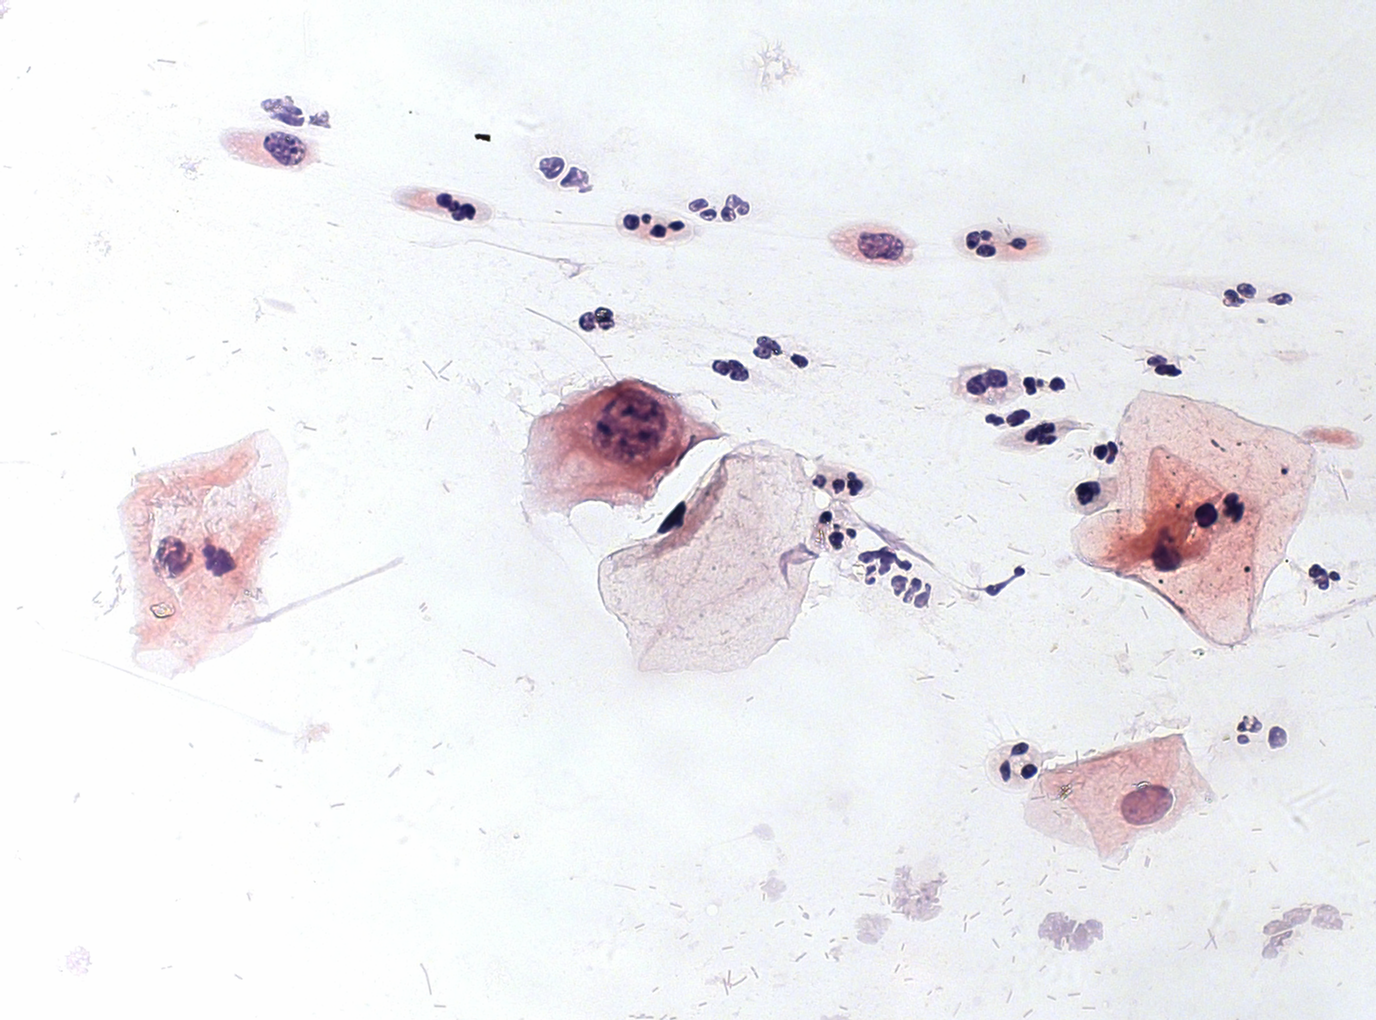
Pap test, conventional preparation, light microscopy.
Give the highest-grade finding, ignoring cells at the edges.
Atypical or low-grade squamous change (ASC-US or LSIL).
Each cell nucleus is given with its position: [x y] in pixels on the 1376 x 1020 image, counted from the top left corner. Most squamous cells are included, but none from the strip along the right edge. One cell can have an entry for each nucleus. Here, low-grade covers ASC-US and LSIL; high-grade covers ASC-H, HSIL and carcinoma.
- [632 423]: low-grade
- [1208 512]: NILM
- [674 516]: NILM
- [1163 558]: NILM
- [1152 803]: NILM